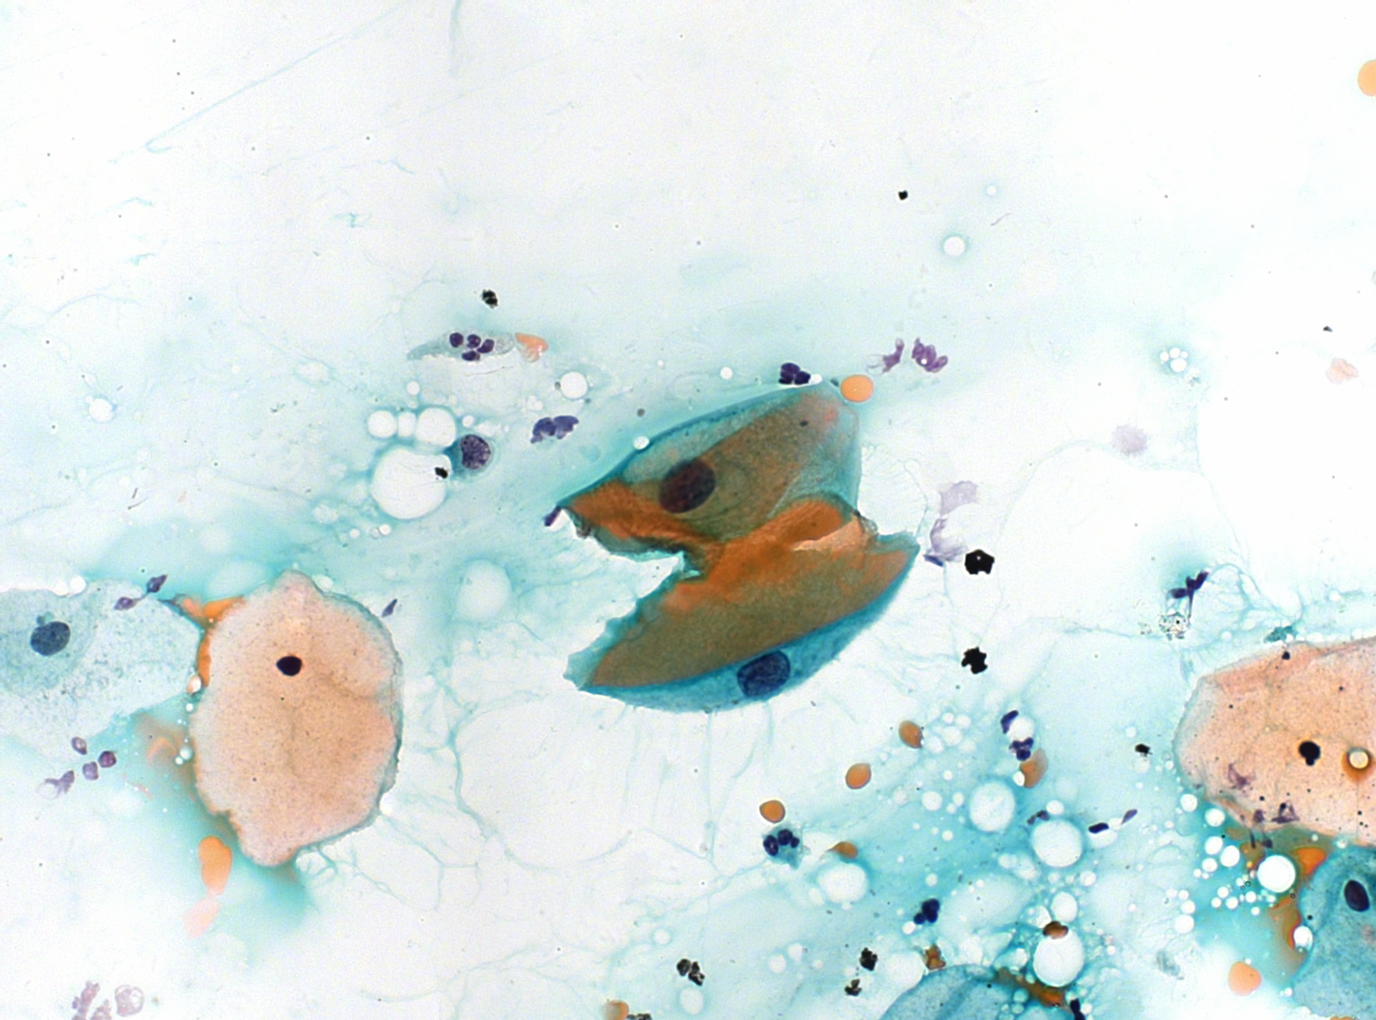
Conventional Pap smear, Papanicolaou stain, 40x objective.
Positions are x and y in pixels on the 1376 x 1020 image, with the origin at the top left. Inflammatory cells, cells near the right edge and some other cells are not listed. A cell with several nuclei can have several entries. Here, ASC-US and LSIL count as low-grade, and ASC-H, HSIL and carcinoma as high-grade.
Low-grade: x=689, y=481; x=766, y=671
Negative for intraepithelial lesion or malignancy (NILM): x=51, y=634; x=292, y=663
Listed nuclei by grade: 2 NILM and 2 low-grade.
Highest grade among these cells: low-grade (ASC-US or LSIL).